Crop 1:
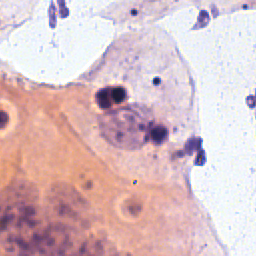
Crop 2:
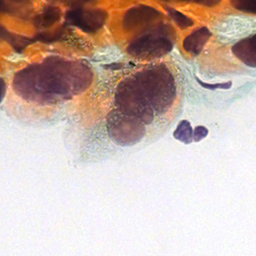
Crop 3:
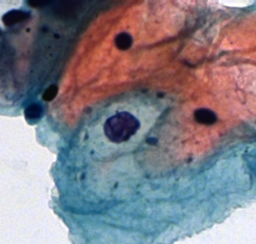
Cervical cytology (conventional smear), Papanicolaou stain.
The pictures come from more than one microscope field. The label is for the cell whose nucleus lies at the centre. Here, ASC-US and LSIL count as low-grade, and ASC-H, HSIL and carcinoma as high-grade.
Crop 1: atypical or low-grade squamous change (ASC-US or LSIL)
Crop 2: high-grade range, ASC-H to squamous cell carcinoma
Crop 3: NILM